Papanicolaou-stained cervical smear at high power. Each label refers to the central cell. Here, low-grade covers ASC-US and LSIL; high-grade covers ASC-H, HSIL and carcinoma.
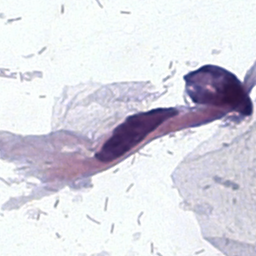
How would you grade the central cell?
Seen here: low-grade (ASC-US or LSIL).